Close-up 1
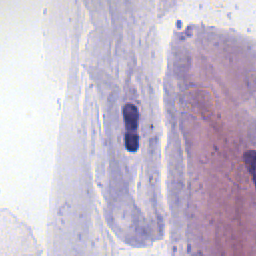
Pap test, conventional preparation, light microscopy.
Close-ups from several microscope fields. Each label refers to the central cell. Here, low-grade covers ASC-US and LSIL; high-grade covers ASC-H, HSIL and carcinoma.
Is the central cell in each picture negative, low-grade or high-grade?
Seen here: negative (NILM).
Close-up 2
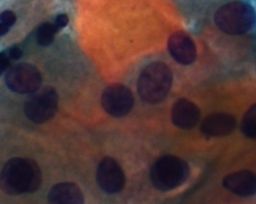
Classified as negative (NILM).
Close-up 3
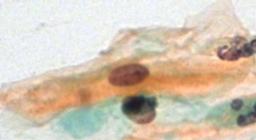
Read as negative (NILM).
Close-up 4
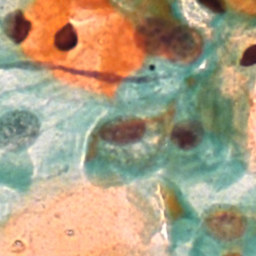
Interpretation: negative (NILM).
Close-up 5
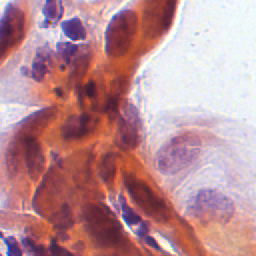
Interpretation: low-grade range, ASC-US to LSIL.
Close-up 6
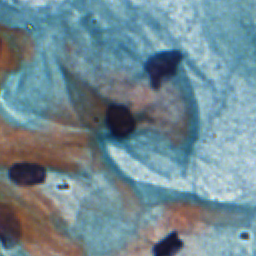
Interpretation: negative (NILM).
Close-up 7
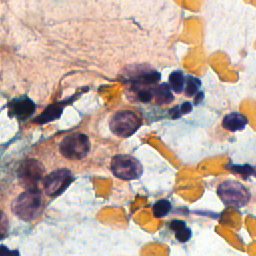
Negative (NILM).
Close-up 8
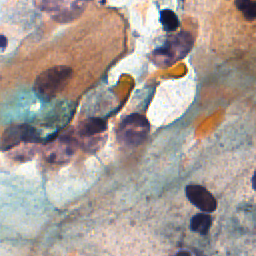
Read as negative (NILM).